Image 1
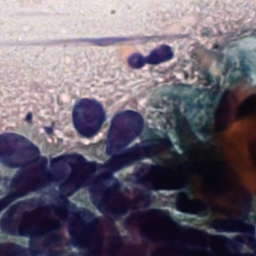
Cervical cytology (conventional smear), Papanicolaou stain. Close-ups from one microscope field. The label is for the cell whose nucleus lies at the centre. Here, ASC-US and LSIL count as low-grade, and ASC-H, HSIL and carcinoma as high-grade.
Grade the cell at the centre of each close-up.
Interpretation: high-grade (ASC-H or worse).
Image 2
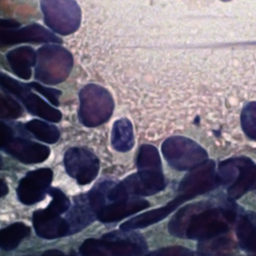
Read as high-grade (ASC-H or worse).
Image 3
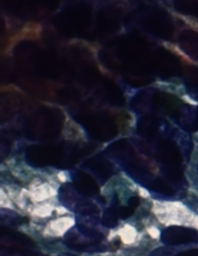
Seen here: high-grade (ASC-H or worse).
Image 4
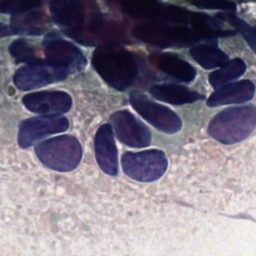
Classified as high-grade (ASC-H or worse).
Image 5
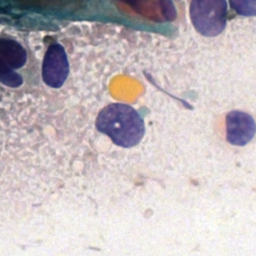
High-grade (ASC-H or worse).
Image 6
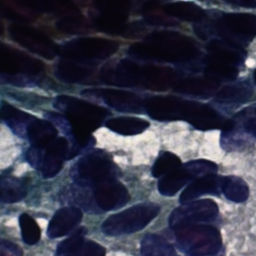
Read as high-grade (ASC-H or worse).